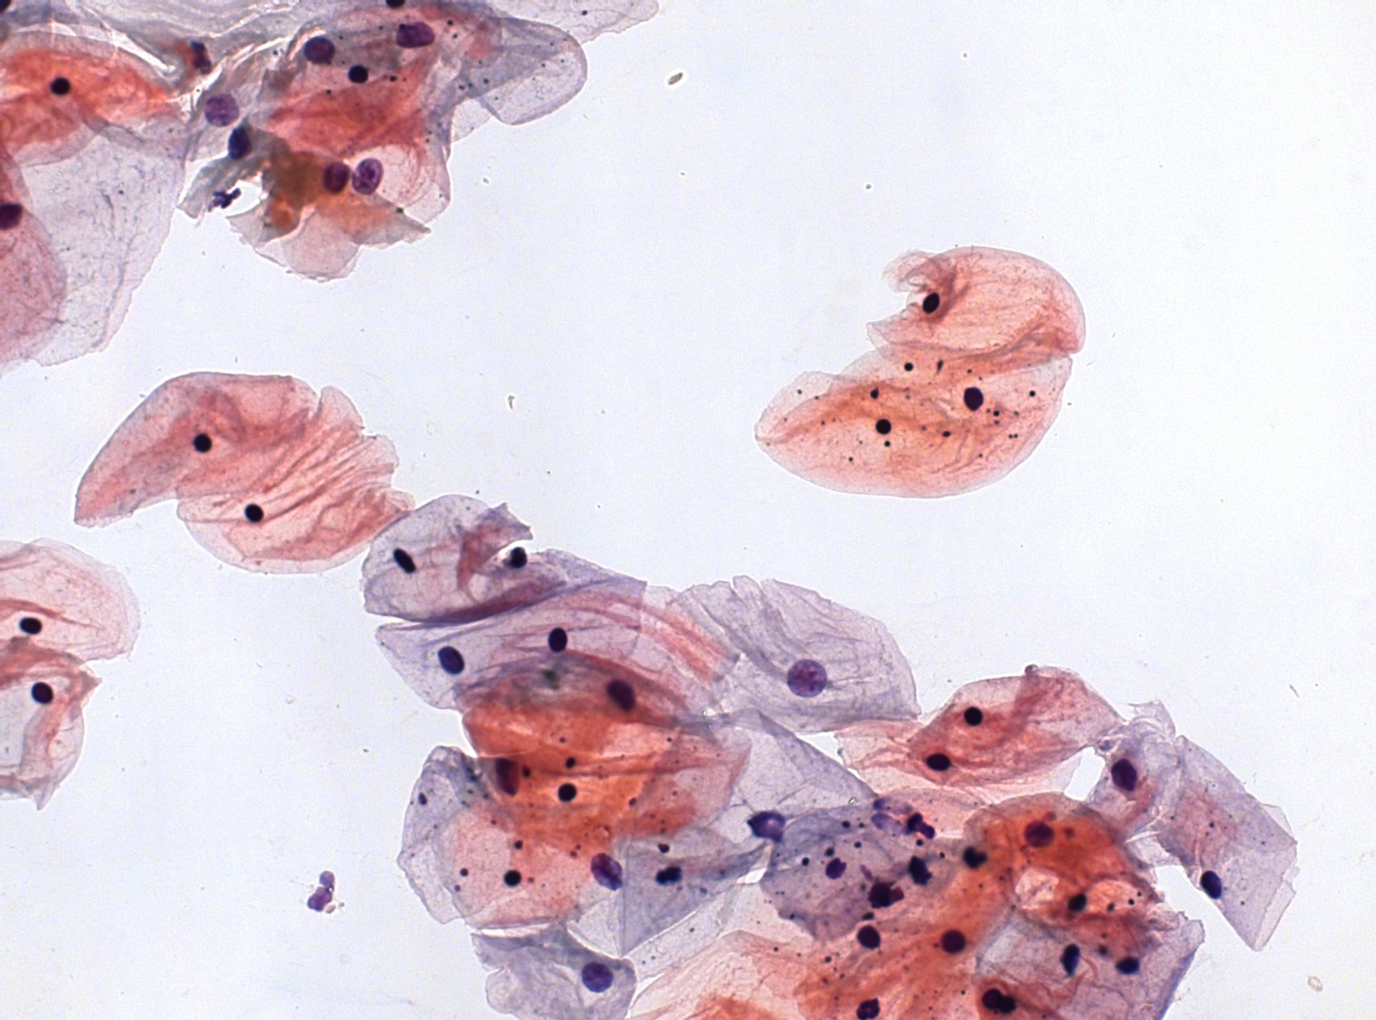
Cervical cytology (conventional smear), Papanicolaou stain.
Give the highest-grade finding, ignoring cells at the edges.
Negative for intraepithelial lesion or malignancy (NILM).
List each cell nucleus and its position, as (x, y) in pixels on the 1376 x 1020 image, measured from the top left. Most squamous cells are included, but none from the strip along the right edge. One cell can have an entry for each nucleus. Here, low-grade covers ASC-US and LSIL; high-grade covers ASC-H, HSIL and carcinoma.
Negative (NILM): (412, 28); (314, 47); (355, 70); (63, 90); (217, 105); (235, 143); (367, 168); (335, 174); (7, 213); (932, 303); (975, 393); (887, 420); (202, 439); (253, 509); (409, 556); (32, 620); (559, 631); (448, 662); (797, 672); (633, 694); (42, 695); (974, 715); (943, 768); (1125, 773); (512, 774); (569, 791); (771, 822); (1040, 836); (834, 863); (607, 865); (515, 870); (673, 872); (1217, 873); (883, 893); (1072, 895); (872, 933); (953, 940); (1073, 951); (1132, 966); (602, 971)